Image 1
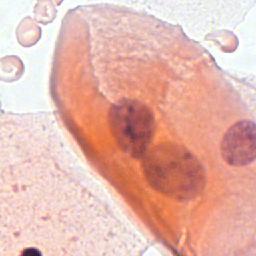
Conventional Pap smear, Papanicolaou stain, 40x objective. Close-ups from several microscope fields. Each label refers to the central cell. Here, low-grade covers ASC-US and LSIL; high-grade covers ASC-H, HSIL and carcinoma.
{"grade": "low-grade"}
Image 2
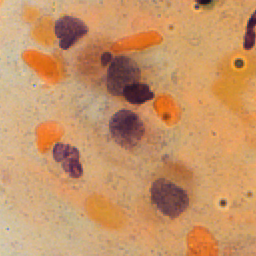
{"grade": "NILM"}
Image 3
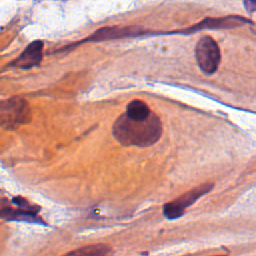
{"grade": "NILM"}
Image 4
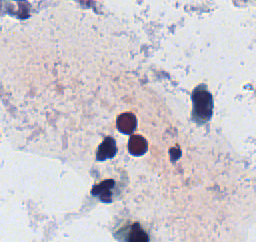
{"grade": "NILM"}
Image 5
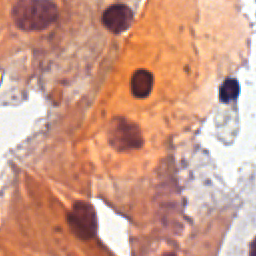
{"grade": "NILM"}
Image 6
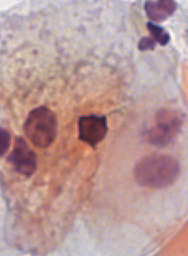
{"grade": "NILM"}